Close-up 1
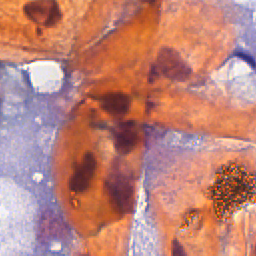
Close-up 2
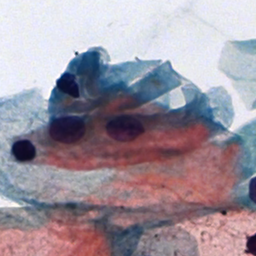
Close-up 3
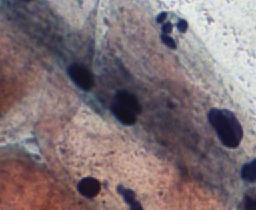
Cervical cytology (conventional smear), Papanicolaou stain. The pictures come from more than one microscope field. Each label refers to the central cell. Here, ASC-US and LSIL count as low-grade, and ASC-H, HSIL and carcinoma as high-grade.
Close-up 1: negative for intraepithelial lesion or malignancy (NILM)
Close-up 2: negative for intraepithelial lesion or malignancy (NILM)
Close-up 3: negative for intraepithelial lesion or malignancy (NILM)